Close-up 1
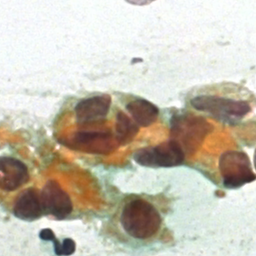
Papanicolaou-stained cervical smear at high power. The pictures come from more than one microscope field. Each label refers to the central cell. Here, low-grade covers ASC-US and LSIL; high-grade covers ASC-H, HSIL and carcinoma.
High-grade.
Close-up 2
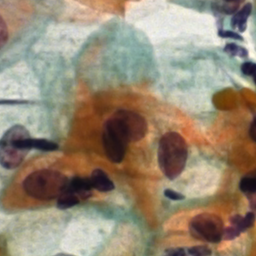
Classified as negative for intraepithelial lesion or malignancy (NILM).
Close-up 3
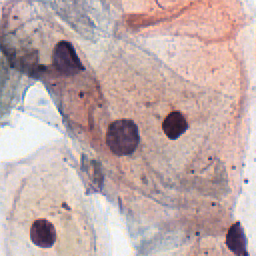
Interpretation: negative for intraepithelial lesion or malignancy (NILM).
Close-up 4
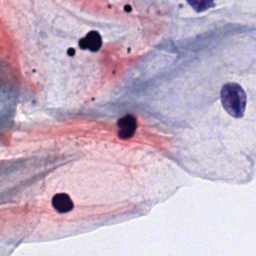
Negative for intraepithelial lesion or malignancy (NILM).
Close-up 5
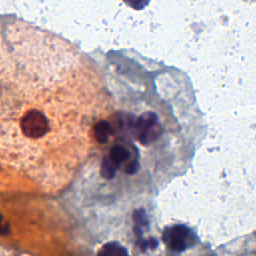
Classified as negative for intraepithelial lesion or malignancy (NILM).